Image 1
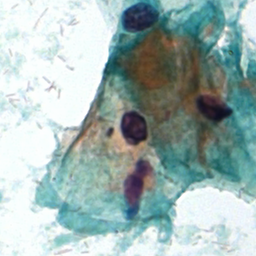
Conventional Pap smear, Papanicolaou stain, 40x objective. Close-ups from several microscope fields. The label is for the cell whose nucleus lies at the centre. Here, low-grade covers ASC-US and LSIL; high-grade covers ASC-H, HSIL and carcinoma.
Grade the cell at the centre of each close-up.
NILM.
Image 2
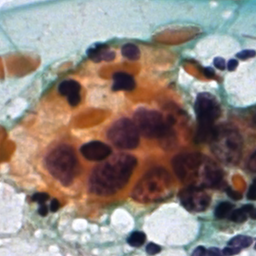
Interpretation: high-grade range, ASC-H to squamous cell carcinoma.
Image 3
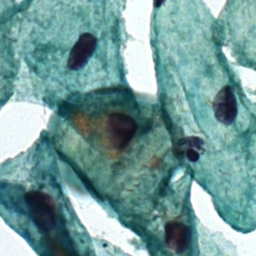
Read as NILM.
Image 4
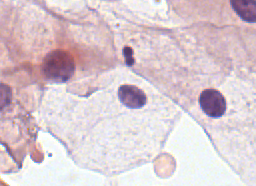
NILM.